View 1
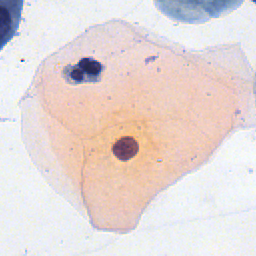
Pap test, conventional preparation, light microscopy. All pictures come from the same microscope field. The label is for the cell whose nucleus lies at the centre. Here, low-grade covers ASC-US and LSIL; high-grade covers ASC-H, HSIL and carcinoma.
Read as negative for intraepithelial lesion or malignancy (NILM).
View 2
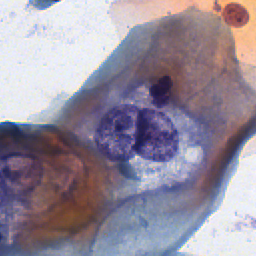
Classified as low-grade range, ASC-US to LSIL.
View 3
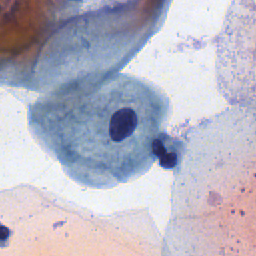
Classified as negative for intraepithelial lesion or malignancy (NILM).